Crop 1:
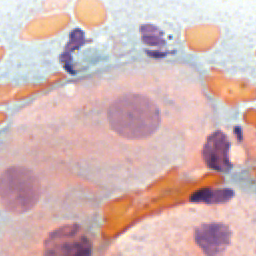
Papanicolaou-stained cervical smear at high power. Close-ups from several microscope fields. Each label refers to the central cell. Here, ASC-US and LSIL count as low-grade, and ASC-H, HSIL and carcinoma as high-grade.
Negative for intraepithelial lesion or malignancy (NILM).
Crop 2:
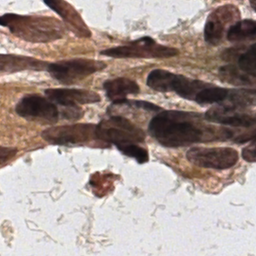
High-grade.
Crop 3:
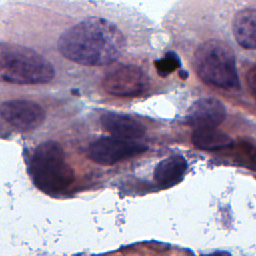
Classified as high-grade.